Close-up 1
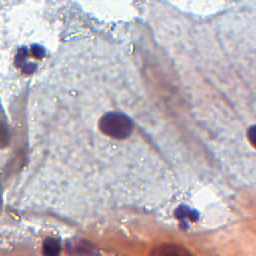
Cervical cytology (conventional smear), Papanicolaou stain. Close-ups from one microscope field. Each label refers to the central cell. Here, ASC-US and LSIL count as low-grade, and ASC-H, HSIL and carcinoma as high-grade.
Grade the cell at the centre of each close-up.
Classified as NILM.
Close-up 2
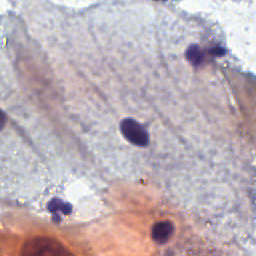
Interpretation: NILM.